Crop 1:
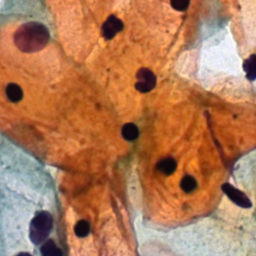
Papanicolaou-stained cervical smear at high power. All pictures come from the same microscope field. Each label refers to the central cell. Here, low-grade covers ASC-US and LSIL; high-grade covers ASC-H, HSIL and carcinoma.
NILM.
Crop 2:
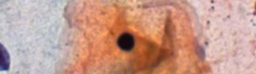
Read as NILM.
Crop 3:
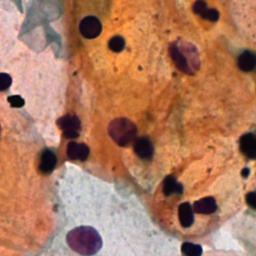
NILM.